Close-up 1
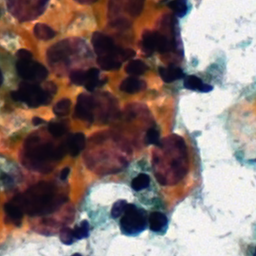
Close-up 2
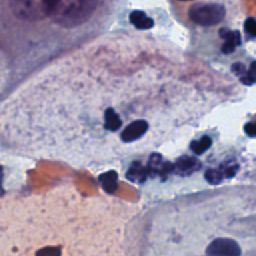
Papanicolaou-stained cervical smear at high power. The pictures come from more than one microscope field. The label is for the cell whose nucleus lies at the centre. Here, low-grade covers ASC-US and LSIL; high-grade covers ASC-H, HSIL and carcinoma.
Close-up 1: high-grade (ASC-H or worse)
Close-up 2: negative (NILM)